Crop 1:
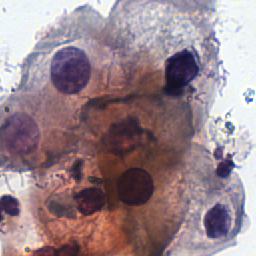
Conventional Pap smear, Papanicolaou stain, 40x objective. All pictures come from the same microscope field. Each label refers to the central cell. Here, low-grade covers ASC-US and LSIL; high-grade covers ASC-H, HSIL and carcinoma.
Read as low-grade.
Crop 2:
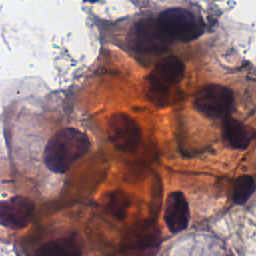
Read as low-grade.
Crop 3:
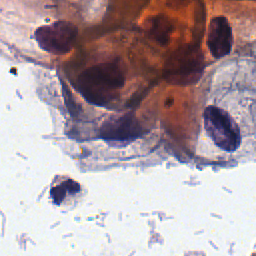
Seen here: low-grade.
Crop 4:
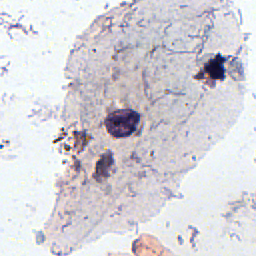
Classified as negative for intraepithelial lesion or malignancy (NILM).